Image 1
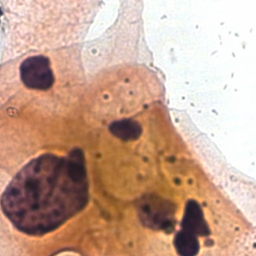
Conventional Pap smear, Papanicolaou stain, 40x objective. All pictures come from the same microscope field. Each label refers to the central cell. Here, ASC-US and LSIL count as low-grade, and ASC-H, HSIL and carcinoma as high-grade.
Seen here: low-grade range, ASC-US to LSIL.
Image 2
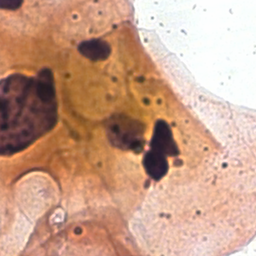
Seen here: low-grade range, ASC-US to LSIL.
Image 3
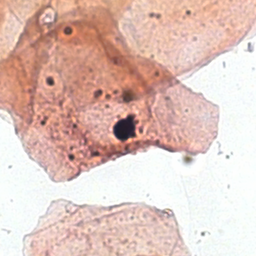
Seen here: negative (NILM).